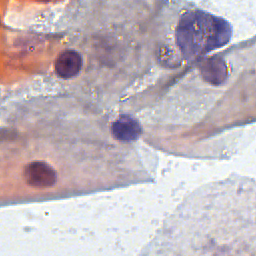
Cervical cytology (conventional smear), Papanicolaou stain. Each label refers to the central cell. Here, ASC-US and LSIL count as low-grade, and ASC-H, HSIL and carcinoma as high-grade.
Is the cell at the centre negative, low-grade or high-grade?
NILM.